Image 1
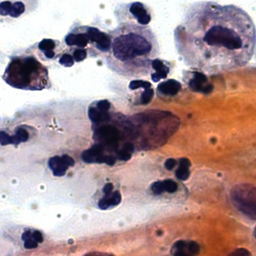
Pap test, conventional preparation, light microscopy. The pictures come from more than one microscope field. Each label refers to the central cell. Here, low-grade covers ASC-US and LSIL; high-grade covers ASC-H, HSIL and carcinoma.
Interpretation: low-grade range, ASC-US to LSIL.
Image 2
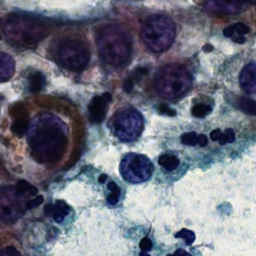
High-grade squamous abnormality (ASC-H, HSIL or carcinoma).
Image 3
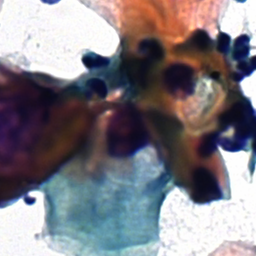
Interpretation: low-grade range, ASC-US to LSIL.
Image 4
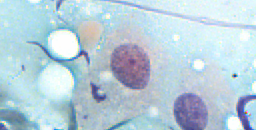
Seen here: NILM.
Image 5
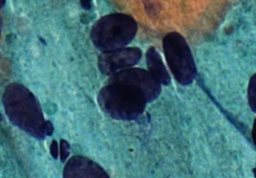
Seen here: high-grade squamous abnormality (ASC-H, HSIL or carcinoma).
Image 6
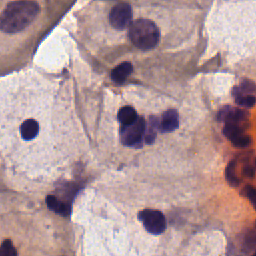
Interpretation: NILM.